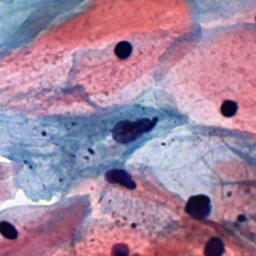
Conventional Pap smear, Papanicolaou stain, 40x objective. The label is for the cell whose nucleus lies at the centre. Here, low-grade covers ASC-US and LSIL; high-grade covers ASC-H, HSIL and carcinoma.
NILM.